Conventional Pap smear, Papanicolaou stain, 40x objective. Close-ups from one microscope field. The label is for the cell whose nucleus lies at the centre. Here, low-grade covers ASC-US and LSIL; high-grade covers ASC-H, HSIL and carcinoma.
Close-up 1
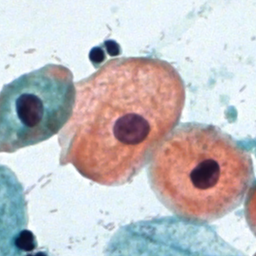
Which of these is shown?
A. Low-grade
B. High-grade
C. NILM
C. NILM
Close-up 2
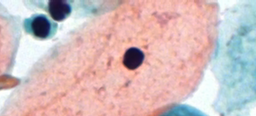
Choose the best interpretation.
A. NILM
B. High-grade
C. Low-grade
A. NILM
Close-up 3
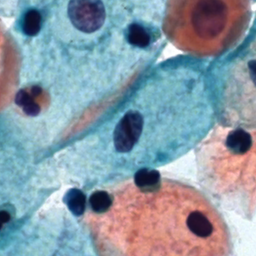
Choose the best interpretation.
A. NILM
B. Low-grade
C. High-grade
A. NILM